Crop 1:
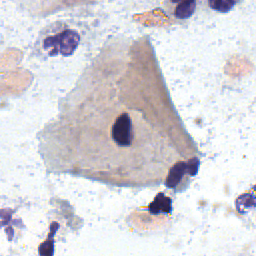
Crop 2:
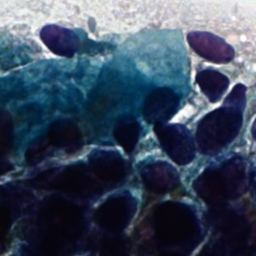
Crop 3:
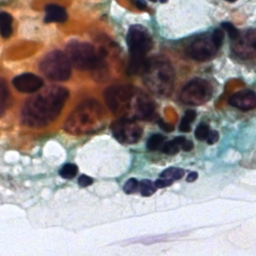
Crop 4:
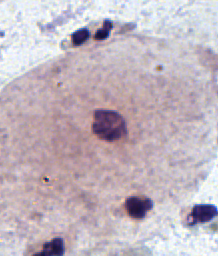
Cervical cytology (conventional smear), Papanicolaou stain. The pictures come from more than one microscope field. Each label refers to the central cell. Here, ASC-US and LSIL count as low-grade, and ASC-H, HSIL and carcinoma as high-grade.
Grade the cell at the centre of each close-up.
Crop 1: negative (NILM)
Crop 2: high-grade
Crop 3: high-grade
Crop 4: negative (NILM)